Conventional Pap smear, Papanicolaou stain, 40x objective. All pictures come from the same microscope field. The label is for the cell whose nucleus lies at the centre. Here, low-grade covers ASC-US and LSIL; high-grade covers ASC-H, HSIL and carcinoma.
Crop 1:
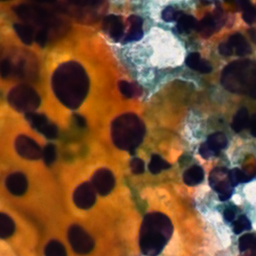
Classified as atypical or low-grade squamous change (ASC-US or LSIL).
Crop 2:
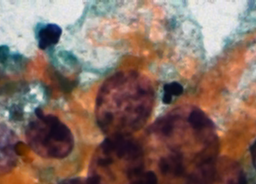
High-grade.
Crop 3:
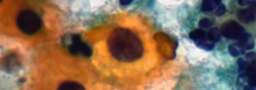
Atypical or low-grade squamous change (ASC-US or LSIL).
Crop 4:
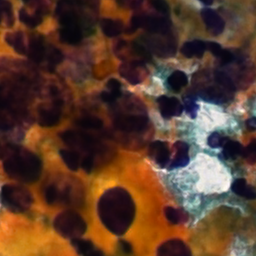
Seen here: high-grade.